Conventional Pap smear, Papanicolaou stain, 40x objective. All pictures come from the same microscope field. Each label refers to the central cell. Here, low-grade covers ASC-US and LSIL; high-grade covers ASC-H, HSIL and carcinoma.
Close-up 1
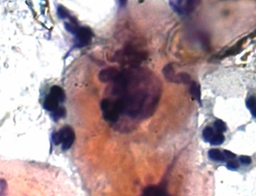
Seen here: low-grade range, ASC-US to LSIL.
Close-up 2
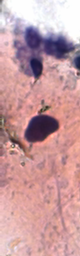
Classified as low-grade range, ASC-US to LSIL.
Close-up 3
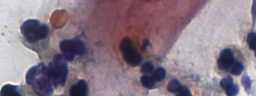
Interpretation: NILM.
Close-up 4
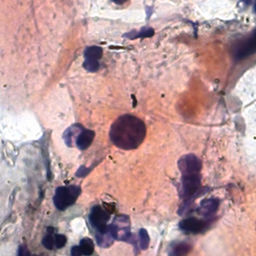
Read as low-grade range, ASC-US to LSIL.
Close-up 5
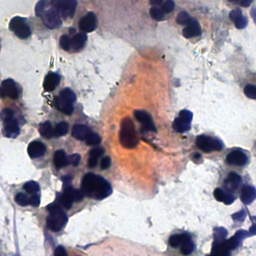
Classified as NILM.